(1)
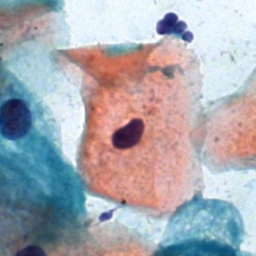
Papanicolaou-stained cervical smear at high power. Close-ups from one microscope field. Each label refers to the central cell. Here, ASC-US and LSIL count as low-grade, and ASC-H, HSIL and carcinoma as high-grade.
{"grade": "NILM"}
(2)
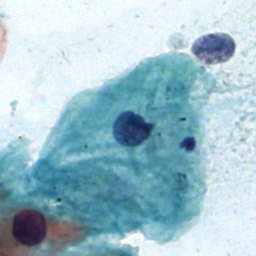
{"grade": "NILM"}
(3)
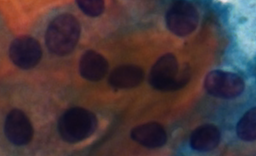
{"grade": "NILM"}
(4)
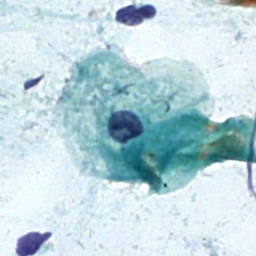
{"grade": "NILM"}
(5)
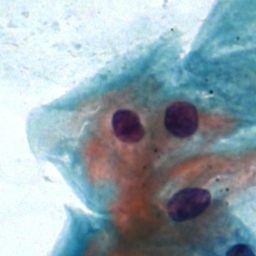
{"grade": "NILM"}